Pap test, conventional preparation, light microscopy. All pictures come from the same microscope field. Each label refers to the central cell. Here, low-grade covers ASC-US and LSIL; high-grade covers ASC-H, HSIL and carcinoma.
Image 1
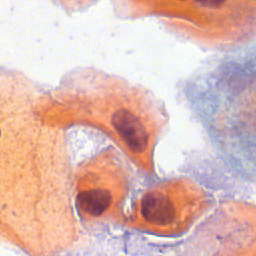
Read as negative (NILM).
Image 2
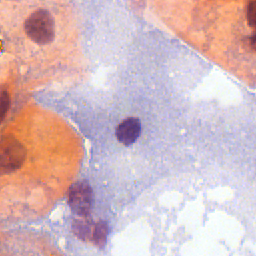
Classified as negative (NILM).
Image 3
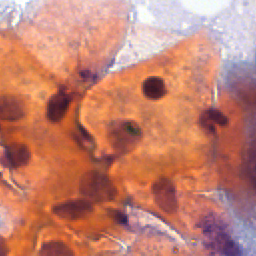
Interpretation: negative (NILM).
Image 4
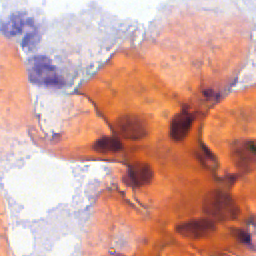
Interpretation: negative (NILM).
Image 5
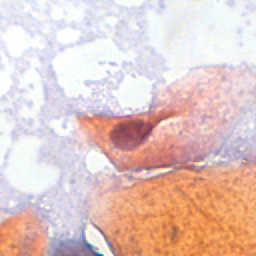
Classified as negative (NILM).
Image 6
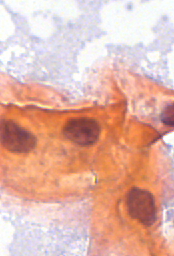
Interpretation: negative (NILM).